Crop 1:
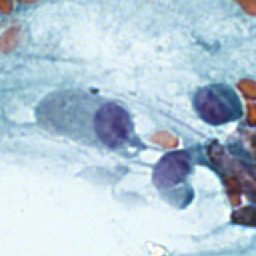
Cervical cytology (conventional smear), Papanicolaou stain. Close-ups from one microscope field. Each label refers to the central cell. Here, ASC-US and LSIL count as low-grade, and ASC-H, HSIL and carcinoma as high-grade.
Classified as NILM.
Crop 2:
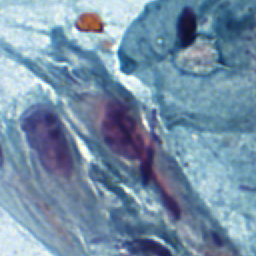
Interpretation: low-grade range, ASC-US to LSIL.
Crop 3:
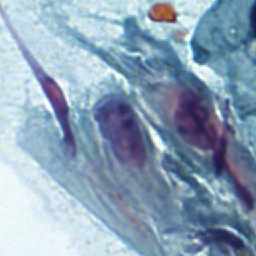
Seen here: low-grade range, ASC-US to LSIL.
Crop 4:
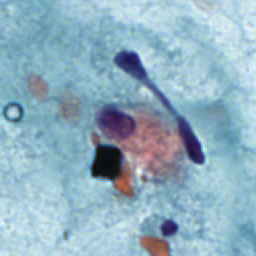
Interpretation: NILM.
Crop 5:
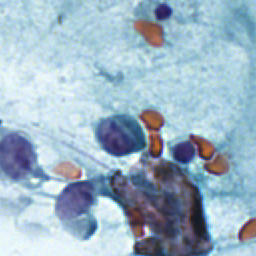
Read as NILM.
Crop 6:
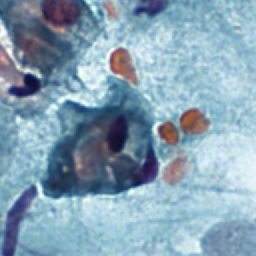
Classified as NILM.
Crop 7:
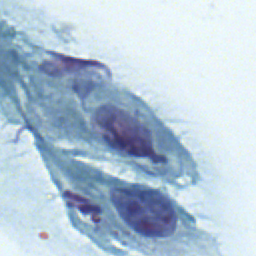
Read as low-grade range, ASC-US to LSIL.
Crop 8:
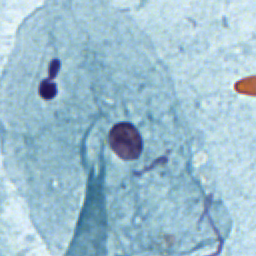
Interpretation: NILM.